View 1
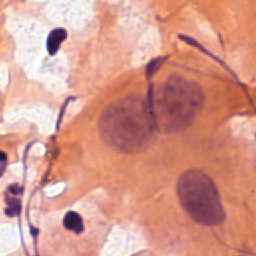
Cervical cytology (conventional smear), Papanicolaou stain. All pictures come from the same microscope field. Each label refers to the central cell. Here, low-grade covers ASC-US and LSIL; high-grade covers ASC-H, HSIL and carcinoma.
Grade: low-grade (ASC-US or LSIL)
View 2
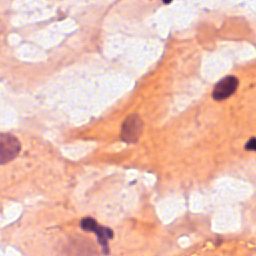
Grade: NILM
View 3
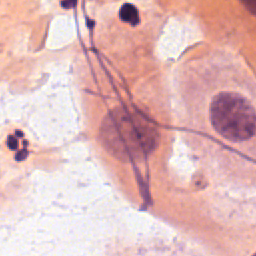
Grade: low-grade (ASC-US or LSIL)
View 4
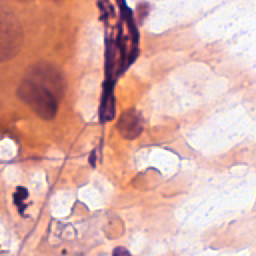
Grade: NILM
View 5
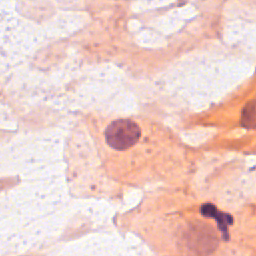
Grade: NILM
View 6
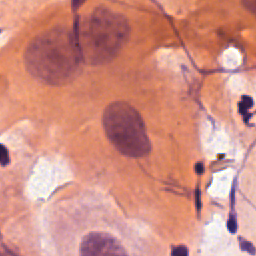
Grade: low-grade (ASC-US or LSIL)